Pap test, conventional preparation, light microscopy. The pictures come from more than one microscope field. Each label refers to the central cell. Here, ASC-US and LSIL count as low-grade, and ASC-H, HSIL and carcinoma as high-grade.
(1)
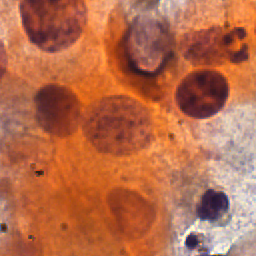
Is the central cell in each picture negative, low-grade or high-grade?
Read as low-grade (ASC-US or LSIL).
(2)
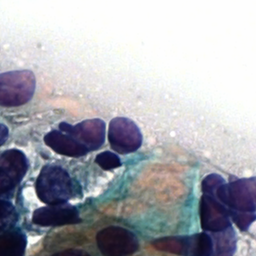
Read as high-grade.
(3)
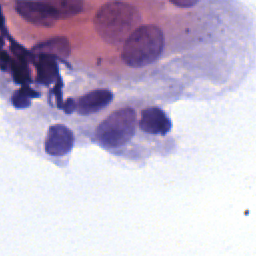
Seen here: negative (NILM).
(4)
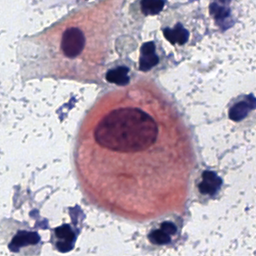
Read as low-grade (ASC-US or LSIL).